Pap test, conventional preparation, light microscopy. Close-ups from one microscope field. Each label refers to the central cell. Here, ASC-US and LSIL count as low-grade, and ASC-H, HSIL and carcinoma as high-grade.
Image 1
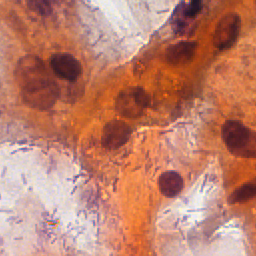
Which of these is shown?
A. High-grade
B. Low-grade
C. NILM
C. NILM
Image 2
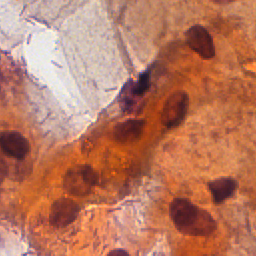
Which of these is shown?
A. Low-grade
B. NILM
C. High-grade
B. NILM